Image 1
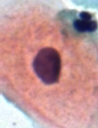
Cervical cytology (conventional smear), Papanicolaou stain.
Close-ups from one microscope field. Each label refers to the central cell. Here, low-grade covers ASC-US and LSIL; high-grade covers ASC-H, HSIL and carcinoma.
Grade: negative (NILM)
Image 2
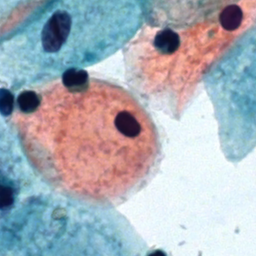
Grade: negative (NILM)
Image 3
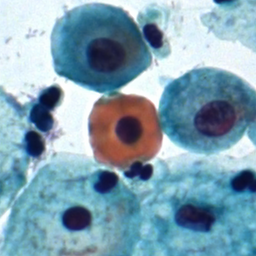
Grade: negative (NILM)
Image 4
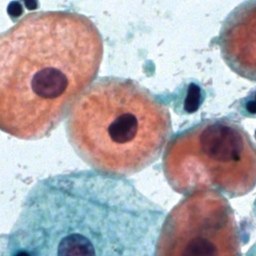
Grade: negative (NILM)